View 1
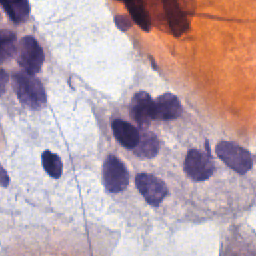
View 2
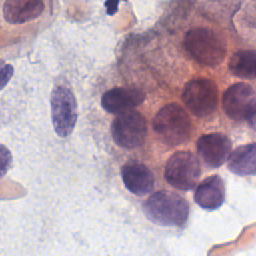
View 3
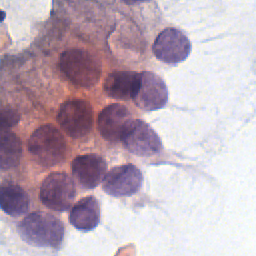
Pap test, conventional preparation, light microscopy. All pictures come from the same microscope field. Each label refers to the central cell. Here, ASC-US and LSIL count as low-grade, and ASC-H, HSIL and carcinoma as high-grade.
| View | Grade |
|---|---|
| 1 | negative (NILM) |
| 2 | negative (NILM) |
| 3 | negative (NILM) |